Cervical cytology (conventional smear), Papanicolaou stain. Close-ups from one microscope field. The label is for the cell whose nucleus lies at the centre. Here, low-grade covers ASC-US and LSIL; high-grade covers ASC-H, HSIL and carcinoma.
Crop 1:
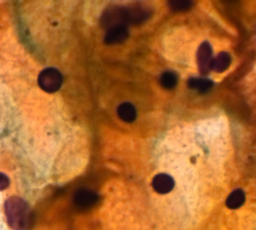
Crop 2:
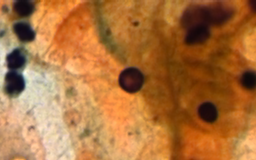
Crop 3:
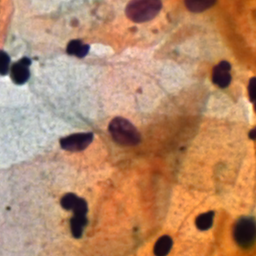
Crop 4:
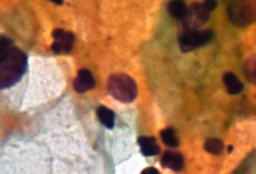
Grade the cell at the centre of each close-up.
Crop 1: negative (NILM)
Crop 2: negative (NILM)
Crop 3: negative (NILM)
Crop 4: negative (NILM)